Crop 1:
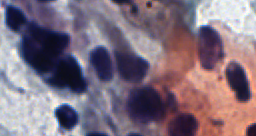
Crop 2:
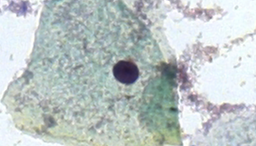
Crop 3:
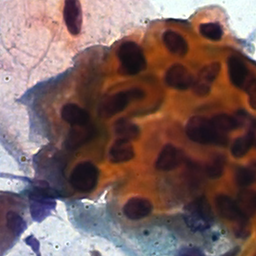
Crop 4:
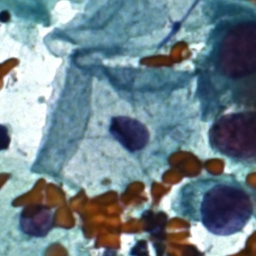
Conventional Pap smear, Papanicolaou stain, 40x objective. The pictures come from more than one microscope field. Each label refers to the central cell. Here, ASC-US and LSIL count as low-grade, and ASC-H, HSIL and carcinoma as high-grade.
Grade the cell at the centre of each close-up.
Crop 1: negative for intraepithelial lesion or malignancy (NILM)
Crop 2: negative for intraepithelial lesion or malignancy (NILM)
Crop 3: low-grade range, ASC-US to LSIL
Crop 4: negative for intraepithelial lesion or malignancy (NILM)